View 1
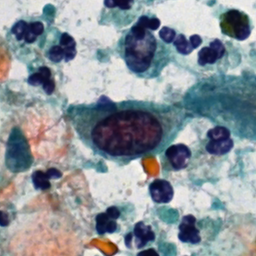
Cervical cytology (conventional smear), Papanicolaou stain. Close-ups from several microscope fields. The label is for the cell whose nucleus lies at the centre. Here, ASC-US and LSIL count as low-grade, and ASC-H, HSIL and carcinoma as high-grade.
Grade: high-grade
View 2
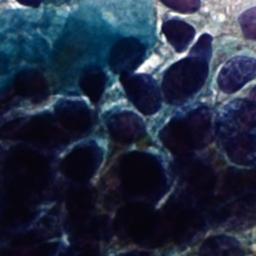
Grade: high-grade
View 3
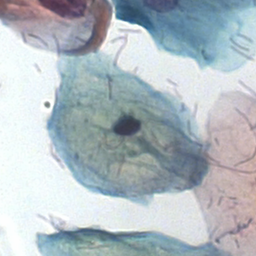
Grade: negative for intraepithelial lesion or malignancy (NILM)